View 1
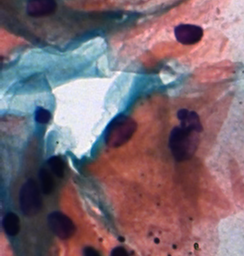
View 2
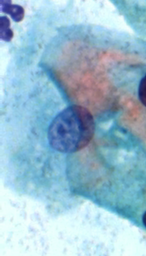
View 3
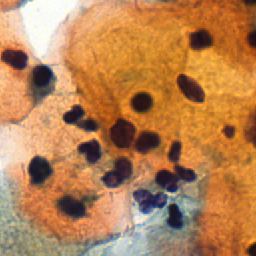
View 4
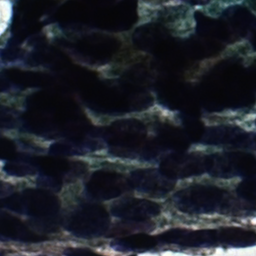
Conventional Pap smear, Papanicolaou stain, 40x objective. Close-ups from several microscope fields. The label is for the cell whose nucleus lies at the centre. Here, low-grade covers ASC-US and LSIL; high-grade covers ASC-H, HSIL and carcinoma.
View 1: negative (NILM)
View 2: negative (NILM)
View 3: negative (NILM)
View 4: high-grade